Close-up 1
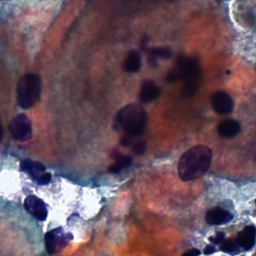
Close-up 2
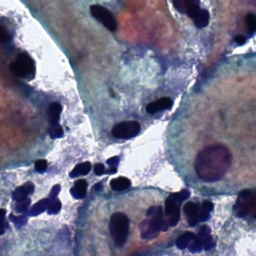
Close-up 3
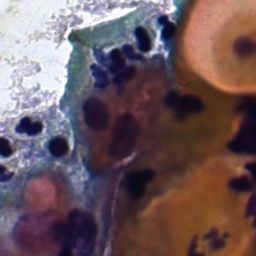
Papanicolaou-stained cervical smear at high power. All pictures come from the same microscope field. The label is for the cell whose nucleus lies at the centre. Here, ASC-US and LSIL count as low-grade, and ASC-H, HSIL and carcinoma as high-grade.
Close-up 1: negative (NILM)
Close-up 2: negative (NILM)
Close-up 3: negative (NILM)